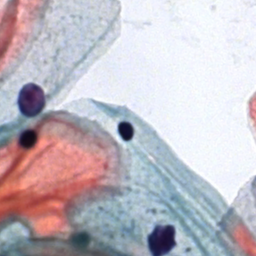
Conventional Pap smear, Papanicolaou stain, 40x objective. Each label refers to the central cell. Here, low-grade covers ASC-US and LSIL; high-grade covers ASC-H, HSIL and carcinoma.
{"grade": "NILM"}